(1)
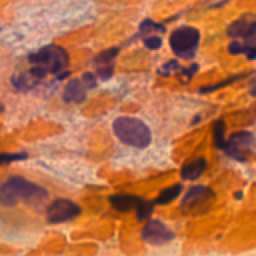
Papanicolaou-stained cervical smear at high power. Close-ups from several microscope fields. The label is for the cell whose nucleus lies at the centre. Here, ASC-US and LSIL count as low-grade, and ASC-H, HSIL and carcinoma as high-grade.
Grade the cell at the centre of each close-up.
NILM.
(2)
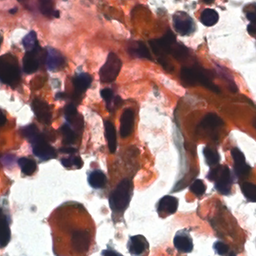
Seen here: high-grade squamous abnormality (ASC-H, HSIL or carcinoma).
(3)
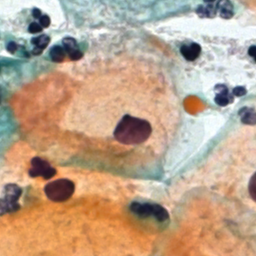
Classified as NILM.
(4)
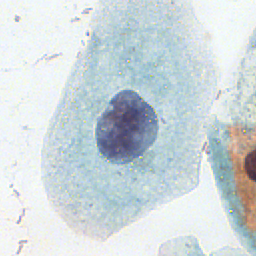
Interpretation: low-grade (ASC-US or LSIL).
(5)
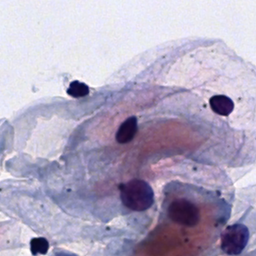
Interpretation: NILM.
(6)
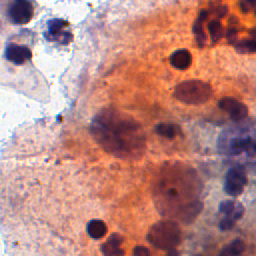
Seen here: low-grade (ASC-US or LSIL).
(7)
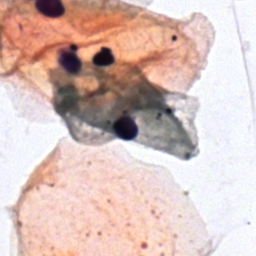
Classified as NILM.
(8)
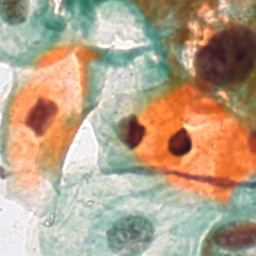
Interpretation: NILM.